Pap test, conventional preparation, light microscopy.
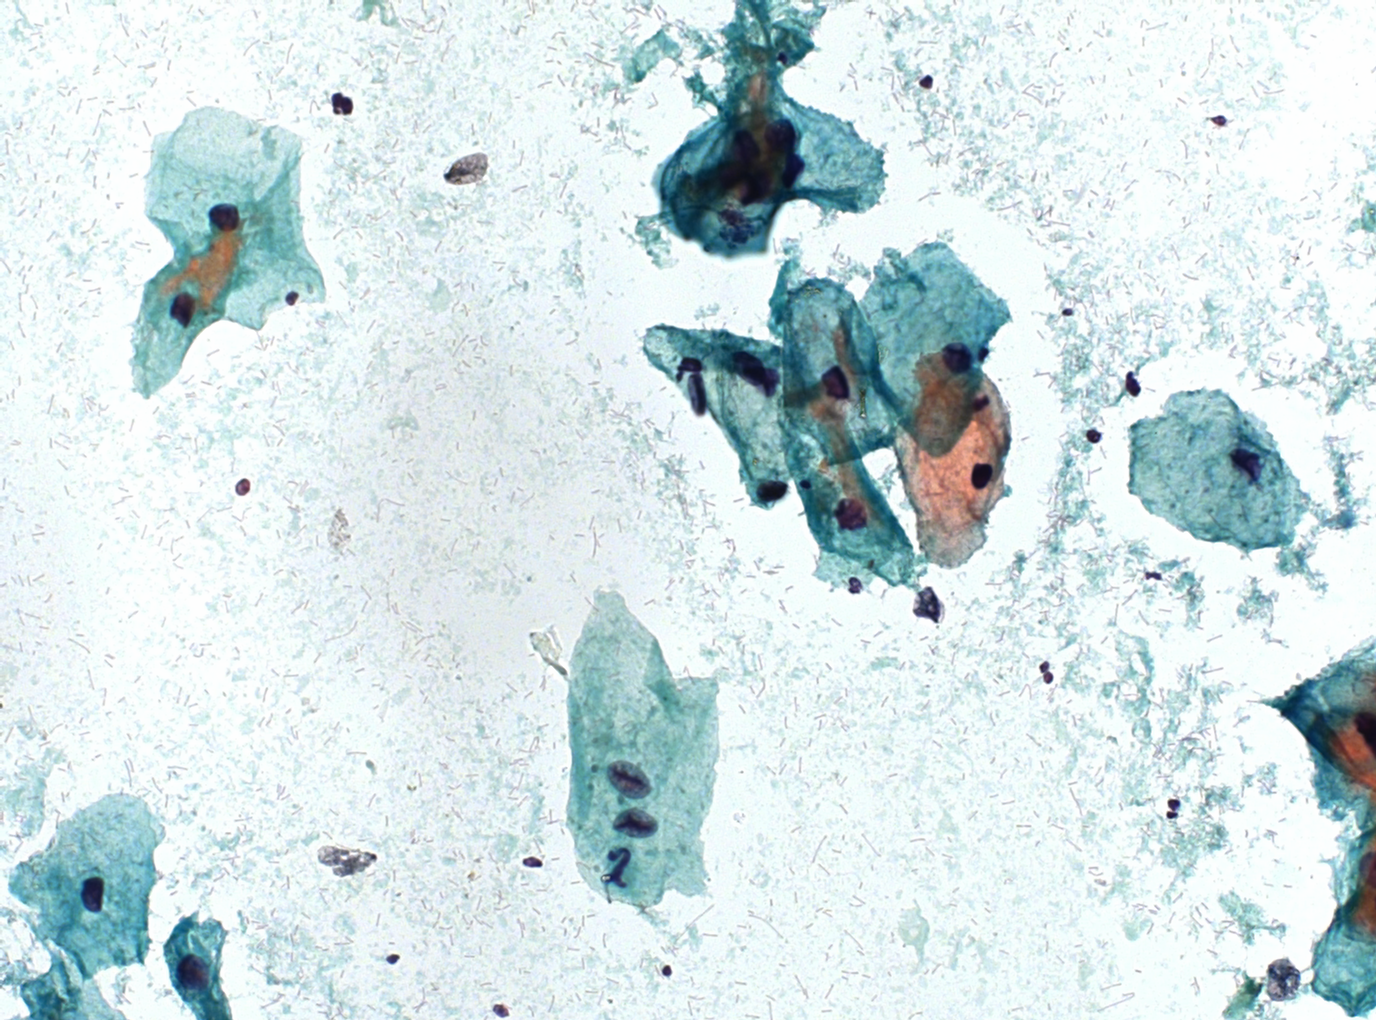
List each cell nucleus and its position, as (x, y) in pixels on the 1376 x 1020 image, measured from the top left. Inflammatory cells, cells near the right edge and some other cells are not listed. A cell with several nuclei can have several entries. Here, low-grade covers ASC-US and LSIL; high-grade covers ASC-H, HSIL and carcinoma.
- (777, 138): NILM
- (745, 148): NILM
- (220, 212): NILM
- (188, 302): NILM
- (957, 357): NILM
- (747, 369): NILM
- (830, 380): NILM
- (695, 389): NILM
- (1247, 459): NILM
- (985, 474): NILM
- (772, 487): NILM
- (855, 507): NILM
- (628, 770): NILM
- (647, 817): NILM
- (98, 889): NILM
- (193, 970): NILM
Listed nuclei by grade: 16 NILM.
Most severe finding listed: negative for intraepithelial lesion or malignancy (NILM).